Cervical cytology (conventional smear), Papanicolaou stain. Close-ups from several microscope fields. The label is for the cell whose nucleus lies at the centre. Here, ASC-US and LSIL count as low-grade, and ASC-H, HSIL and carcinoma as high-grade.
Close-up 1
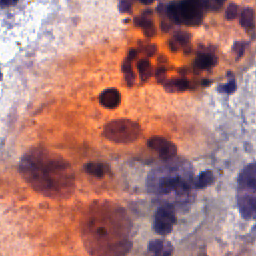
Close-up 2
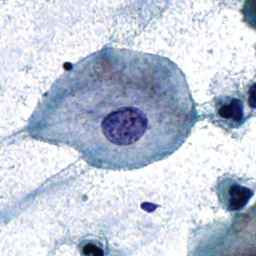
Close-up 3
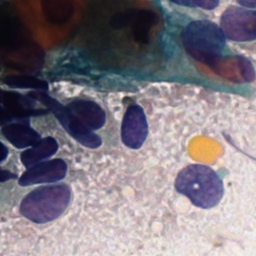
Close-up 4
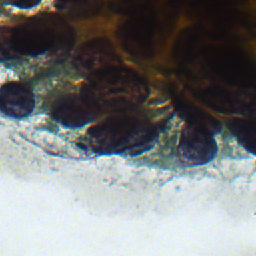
Close-up 1: negative for intraepithelial lesion or malignancy (NILM)
Close-up 2: low-grade range, ASC-US to LSIL
Close-up 3: high-grade (ASC-H or worse)
Close-up 4: high-grade (ASC-H or worse)